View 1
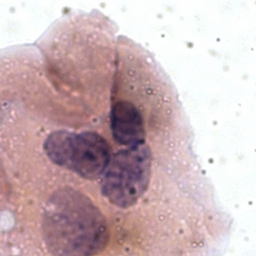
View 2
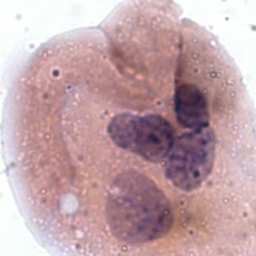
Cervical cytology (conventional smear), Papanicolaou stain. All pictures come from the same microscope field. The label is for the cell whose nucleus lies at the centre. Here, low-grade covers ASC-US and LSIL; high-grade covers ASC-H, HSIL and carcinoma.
View 1: atypical or low-grade squamous change (ASC-US or LSIL)
View 2: atypical or low-grade squamous change (ASC-US or LSIL)